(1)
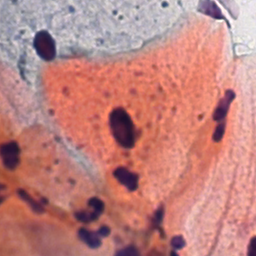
Cervical cytology (conventional smear), Papanicolaou stain.
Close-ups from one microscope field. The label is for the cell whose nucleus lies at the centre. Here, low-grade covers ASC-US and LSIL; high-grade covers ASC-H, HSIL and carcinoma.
Negative (NILM).
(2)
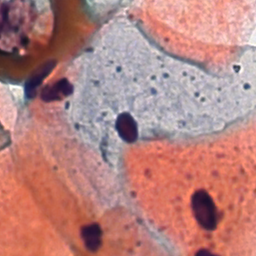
Interpretation: negative (NILM).
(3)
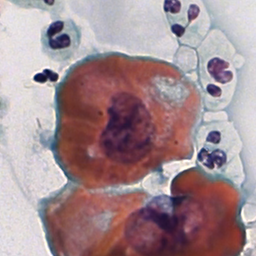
Low-grade.
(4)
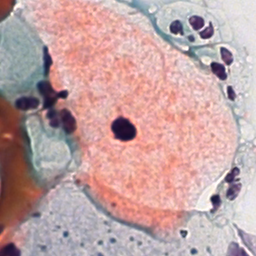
Seen here: negative (NILM).
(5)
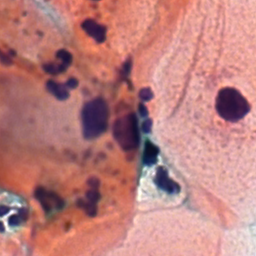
Negative (NILM).